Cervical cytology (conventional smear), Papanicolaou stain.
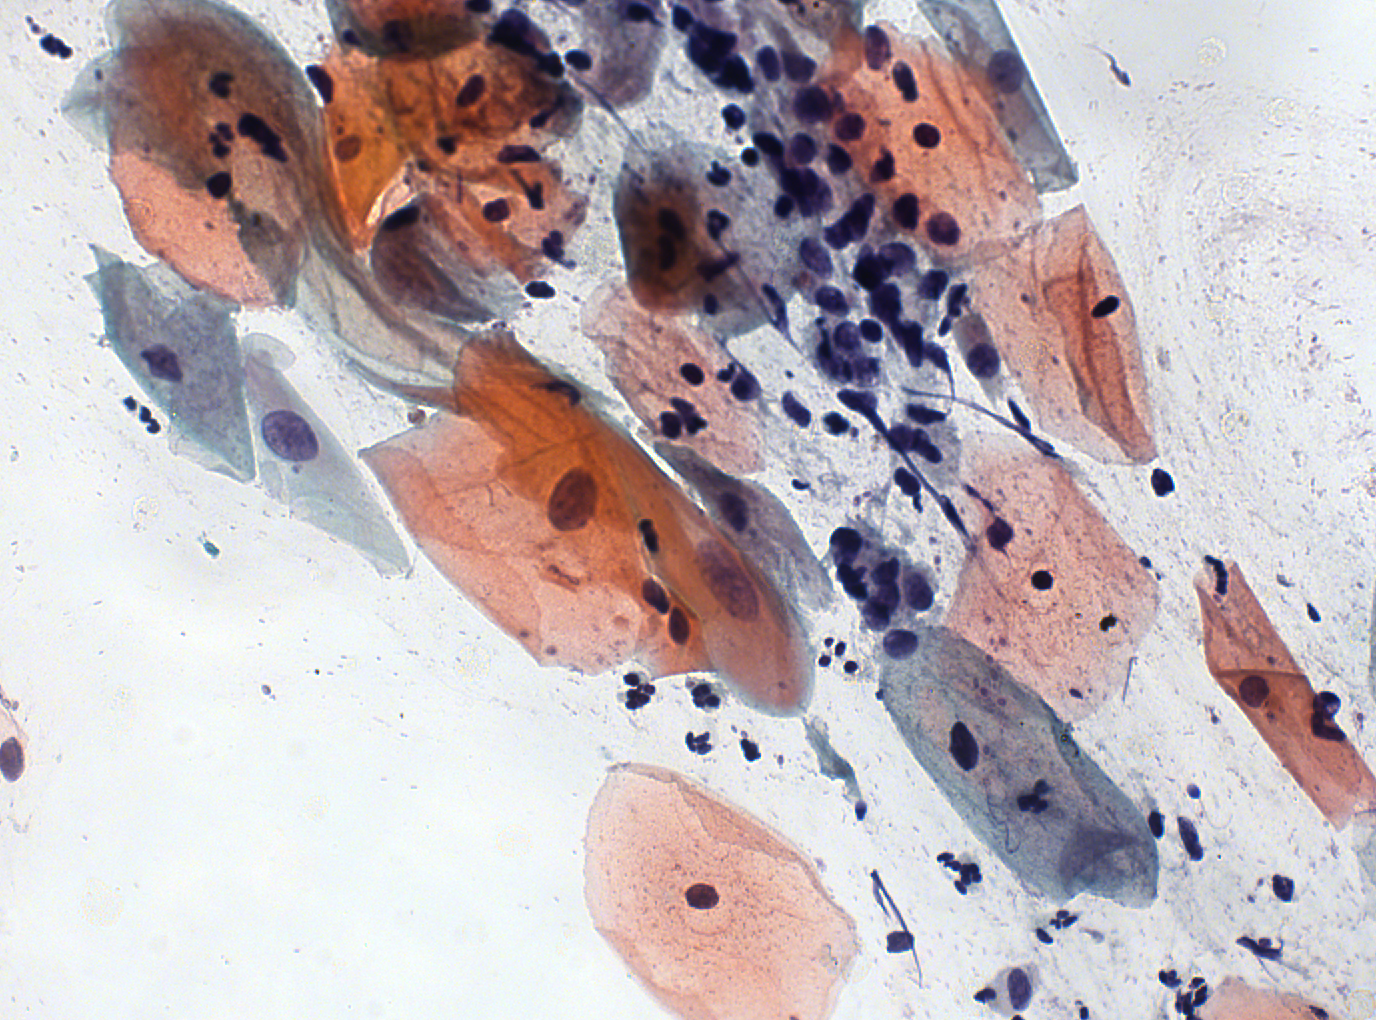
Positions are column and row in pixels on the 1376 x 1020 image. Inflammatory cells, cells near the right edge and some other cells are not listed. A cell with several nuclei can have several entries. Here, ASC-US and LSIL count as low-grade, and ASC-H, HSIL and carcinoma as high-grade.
NILM at column 879, row 43
NILM at column 764, row 64
NILM at column 795, row 68
NILM at column 1000, row 79
NILM at column 223, row 80
NILM at column 477, row 90
NILM at column 925, row 137
NILM at column 803, row 162
NILM at column 220, row 172
NILM at column 503, row 212
NILM at column 402, row 220
NILM at column 670, row 227
NILM at column 670, row 250
NILM at column 817, row 260
NILM at column 895, row 262
NILM at column 829, row 292
NILM at column 1095, row 308
NILM at column 847, row 323
NILM at column 839, row 362
NILM at column 163, row 364
NILM at column 980, row 364
NILM at column 698, row 377
Low-grade at column 290, row 436
Low-grade at column 578, row 501
NILM at column 740, row 510
NILM at column 839, row 540
NILM at column 883, row 562
Low-grade at column 724, row 575
NILM at column 1039, row 577
NILM at column 913, row 591
NILM at column 660, row 594
NILM at column 890, row 595
NILM at column 882, row 602
NILM at column 677, row 629
NILM at column 905, row 631
NILM at column 1240, row 686
NILM at column 967, row 745
NILM at column 703, row 892
NILM at column 1027, row 995
Listed nuclei by grade: 36 NILM and 3 low-grade.
Most severe finding listed: low-grade (ASC-US or LSIL).